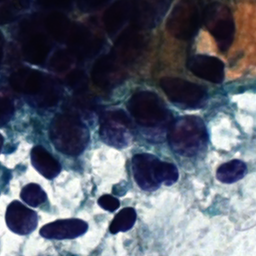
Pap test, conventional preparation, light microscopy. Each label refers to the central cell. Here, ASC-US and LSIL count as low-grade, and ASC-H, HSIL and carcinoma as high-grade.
Read as high-grade (ASC-H or worse).